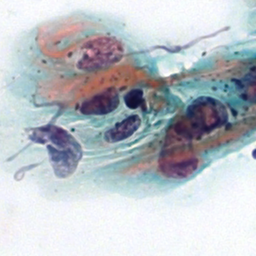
Conventional Pap smear, Papanicolaou stain, 40x objective.
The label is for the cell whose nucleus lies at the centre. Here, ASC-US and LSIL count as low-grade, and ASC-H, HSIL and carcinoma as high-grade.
Grade: high-grade squamous abnormality (ASC-H, HSIL or carcinoma)